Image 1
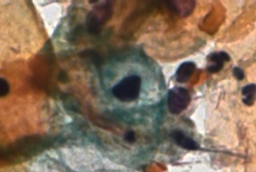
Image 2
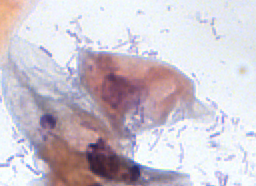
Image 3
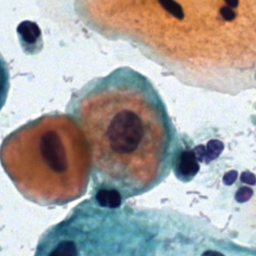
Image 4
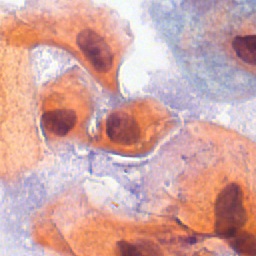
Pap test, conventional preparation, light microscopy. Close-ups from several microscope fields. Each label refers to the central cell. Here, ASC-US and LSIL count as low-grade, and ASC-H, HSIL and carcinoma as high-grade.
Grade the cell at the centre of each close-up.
Image 1: NILM
Image 2: low-grade range, ASC-US to LSIL
Image 3: NILM
Image 4: NILM